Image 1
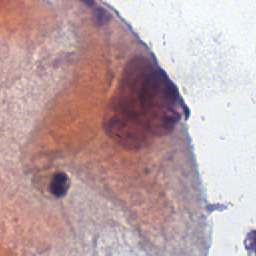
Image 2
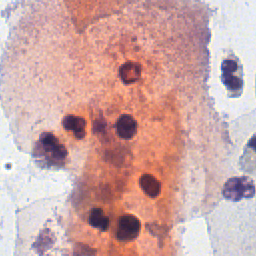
Cervical cytology (conventional smear), Papanicolaou stain.
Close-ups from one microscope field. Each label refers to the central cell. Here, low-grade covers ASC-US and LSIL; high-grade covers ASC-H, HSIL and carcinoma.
Image 1: low-grade (ASC-US or LSIL)
Image 2: negative for intraepithelial lesion or malignancy (NILM)